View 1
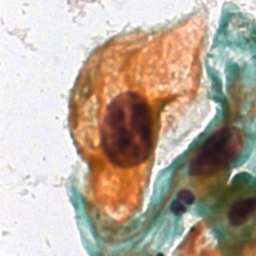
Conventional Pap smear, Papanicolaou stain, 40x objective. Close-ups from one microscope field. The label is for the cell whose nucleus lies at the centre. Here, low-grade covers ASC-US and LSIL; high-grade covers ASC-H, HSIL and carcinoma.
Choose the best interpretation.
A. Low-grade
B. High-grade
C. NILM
A. Low-grade
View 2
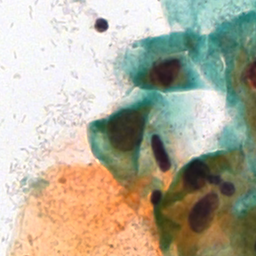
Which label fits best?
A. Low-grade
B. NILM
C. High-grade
B. NILM